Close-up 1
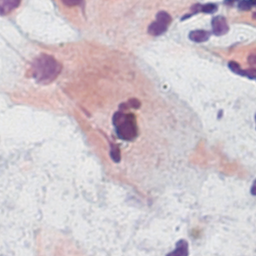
Cervical cytology (conventional smear), Papanicolaou stain.
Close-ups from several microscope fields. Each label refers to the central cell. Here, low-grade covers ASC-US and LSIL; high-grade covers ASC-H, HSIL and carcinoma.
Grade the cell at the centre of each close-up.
Read as negative for intraepithelial lesion or malignancy (NILM).
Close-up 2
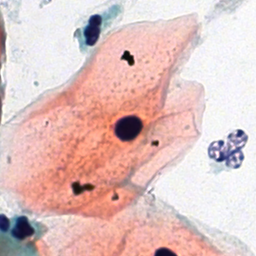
Negative for intraepithelial lesion or malignancy (NILM).